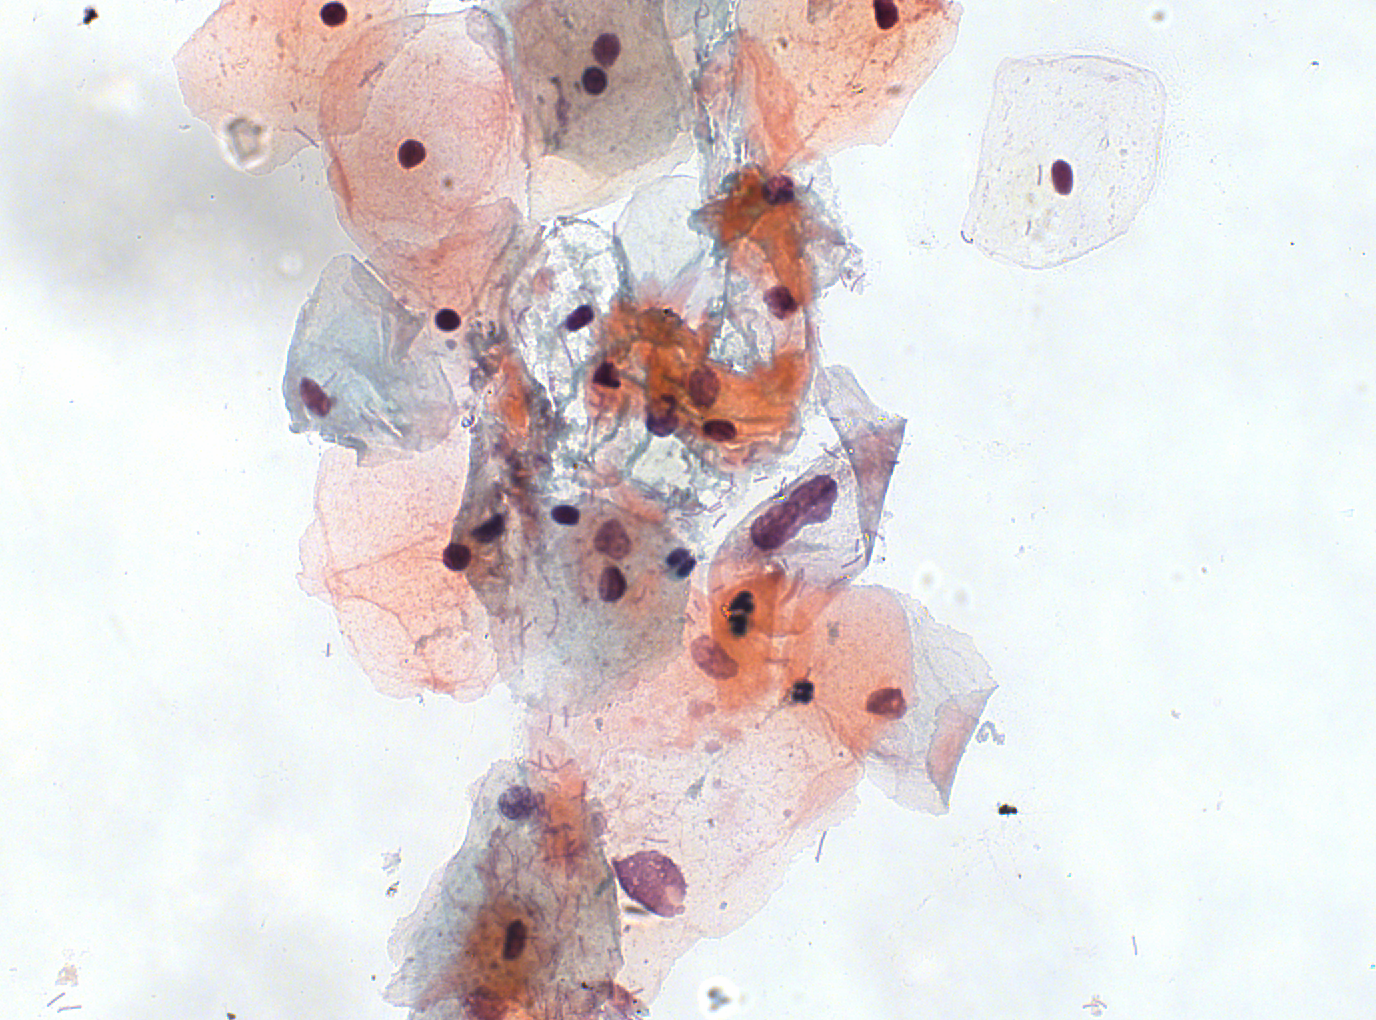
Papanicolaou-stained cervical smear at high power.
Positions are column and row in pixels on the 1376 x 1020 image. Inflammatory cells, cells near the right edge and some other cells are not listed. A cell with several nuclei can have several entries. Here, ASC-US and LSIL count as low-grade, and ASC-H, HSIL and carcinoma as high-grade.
Low-grade: column 810, row 497; column 776, row 523; column 652, row 887
Negative for intraepithelial lesion or malignancy (NILM): column 887, row 12; column 334, row 16; column 604, row 46; column 598, row 70; column 406, row 152; column 1064, row 164; column 774, row 178; column 778, row 306; column 583, row 312; column 450, row 324; column 600, row 377; column 316, row 396; column 709, row 397; column 660, row 422; column 730, row 425; column 566, row 506; column 490, row 532; column 618, row 534; column 456, row 550; column 604, row 582; column 714, row 656; column 900, row 698; column 515, row 803; column 518, row 934
Listed nuclei by grade: 24 NILM and 3 low-grade.
Most severe finding listed: atypical or low-grade squamous change (ASC-US or LSIL).